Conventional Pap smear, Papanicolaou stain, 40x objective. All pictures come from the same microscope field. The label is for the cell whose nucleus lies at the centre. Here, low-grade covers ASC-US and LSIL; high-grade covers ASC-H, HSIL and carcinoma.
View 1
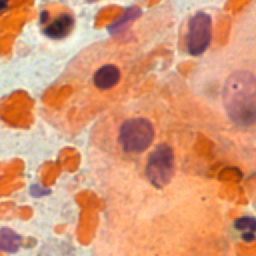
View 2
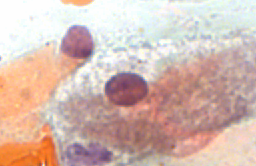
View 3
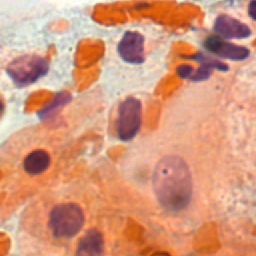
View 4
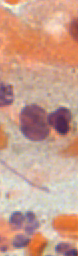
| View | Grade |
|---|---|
| 1 | NILM |
| 2 | NILM |
| 3 | NILM |
| 4 | NILM |